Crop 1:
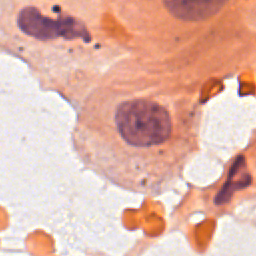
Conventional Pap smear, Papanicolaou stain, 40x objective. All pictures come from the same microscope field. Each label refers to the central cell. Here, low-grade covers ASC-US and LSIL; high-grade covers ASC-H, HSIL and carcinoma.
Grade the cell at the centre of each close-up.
Seen here: low-grade (ASC-US or LSIL).
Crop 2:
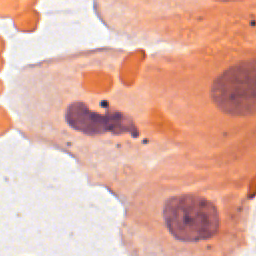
Read as low-grade (ASC-US or LSIL).
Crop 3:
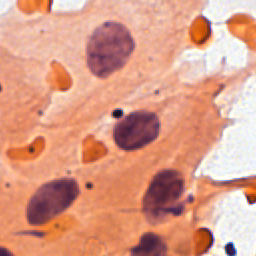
Seen here: low-grade (ASC-US or LSIL).
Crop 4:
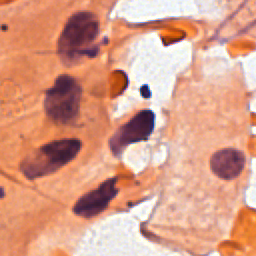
Classified as low-grade (ASC-US or LSIL).
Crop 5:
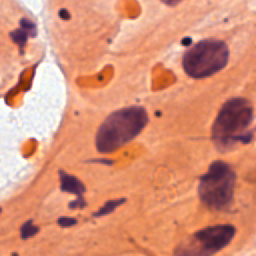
Classified as low-grade (ASC-US or LSIL).
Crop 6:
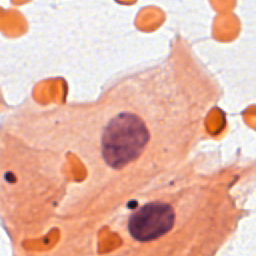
Low-grade (ASC-US or LSIL).